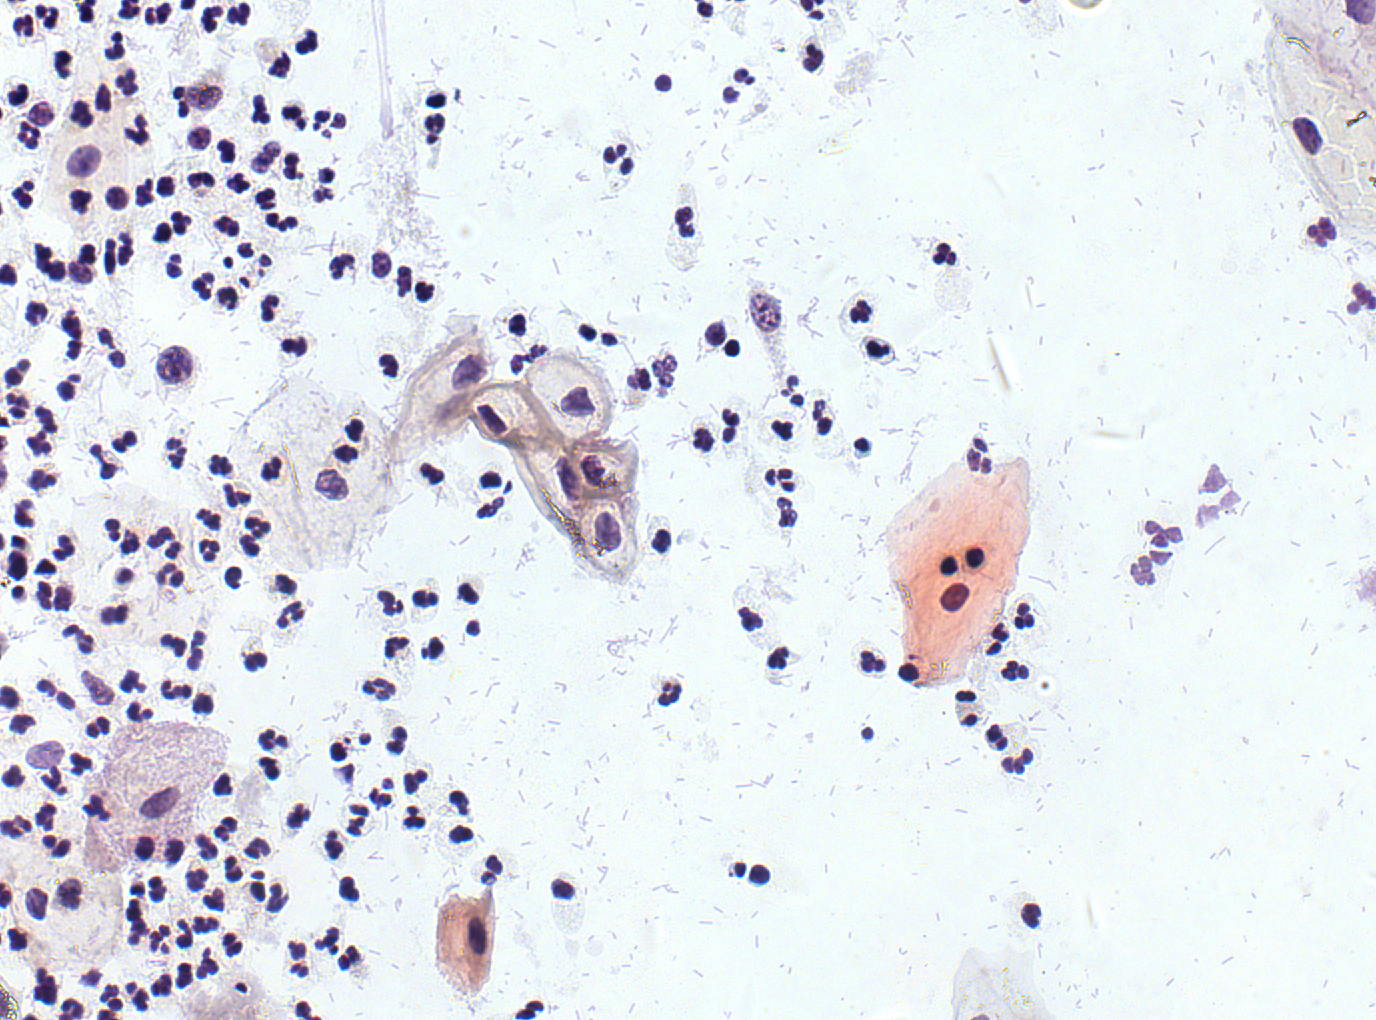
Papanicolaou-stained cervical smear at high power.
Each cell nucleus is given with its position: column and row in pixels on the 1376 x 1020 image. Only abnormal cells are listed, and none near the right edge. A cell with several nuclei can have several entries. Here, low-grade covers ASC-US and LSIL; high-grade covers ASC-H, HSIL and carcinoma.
Low-grade range, ASC-US to LSIL: column 469, row 368; column 573, row 400; column 493, row 418; column 596, row 468; column 570, row 480; column 604, row 533
Highest grade among these cells: low-grade range, ASC-US to LSIL.